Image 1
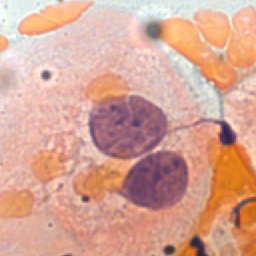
Cervical cytology (conventional smear), Papanicolaou stain.
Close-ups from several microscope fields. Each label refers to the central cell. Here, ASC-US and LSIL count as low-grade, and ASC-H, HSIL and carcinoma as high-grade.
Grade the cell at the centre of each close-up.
Read as low-grade (ASC-US or LSIL).
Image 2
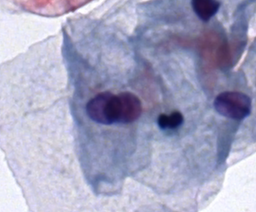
Seen here: NILM.
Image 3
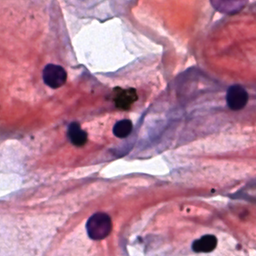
Classified as NILM.
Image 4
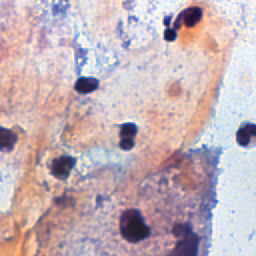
Interpretation: NILM.
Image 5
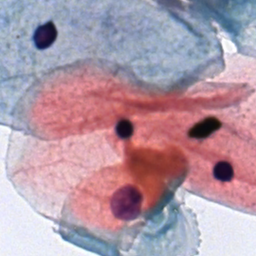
Seen here: NILM.